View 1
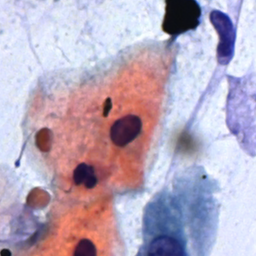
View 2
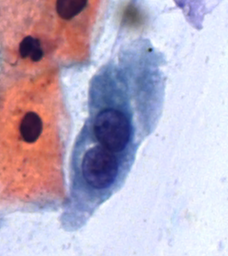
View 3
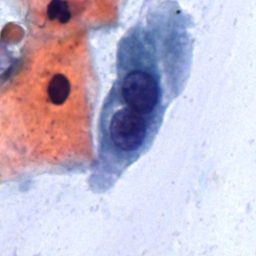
Conventional Pap smear, Papanicolaou stain, 40x objective.
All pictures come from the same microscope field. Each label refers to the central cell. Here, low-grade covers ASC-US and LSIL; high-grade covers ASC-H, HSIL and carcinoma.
View 1: negative (NILM)
View 2: negative (NILM)
View 3: negative (NILM)